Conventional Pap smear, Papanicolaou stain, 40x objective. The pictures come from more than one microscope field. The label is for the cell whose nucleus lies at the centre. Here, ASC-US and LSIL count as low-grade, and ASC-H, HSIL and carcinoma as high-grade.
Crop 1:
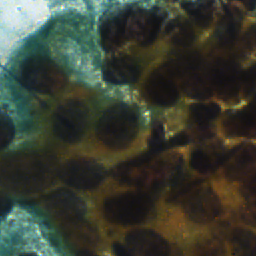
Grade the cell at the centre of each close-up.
Read as high-grade squamous abnormality (ASC-H, HSIL or carcinoma).
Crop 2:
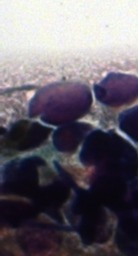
High-grade squamous abnormality (ASC-H, HSIL or carcinoma).
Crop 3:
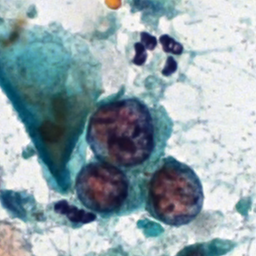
Classified as high-grade squamous abnormality (ASC-H, HSIL or carcinoma).
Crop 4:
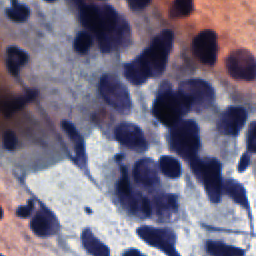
Interpretation: negative for intraepithelial lesion or malignancy (NILM).
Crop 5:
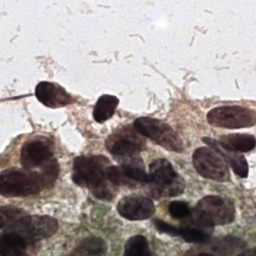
Interpretation: high-grade squamous abnormality (ASC-H, HSIL or carcinoma).
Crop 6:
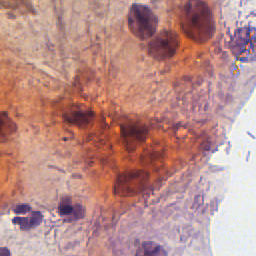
Negative for intraepithelial lesion or malignancy (NILM).